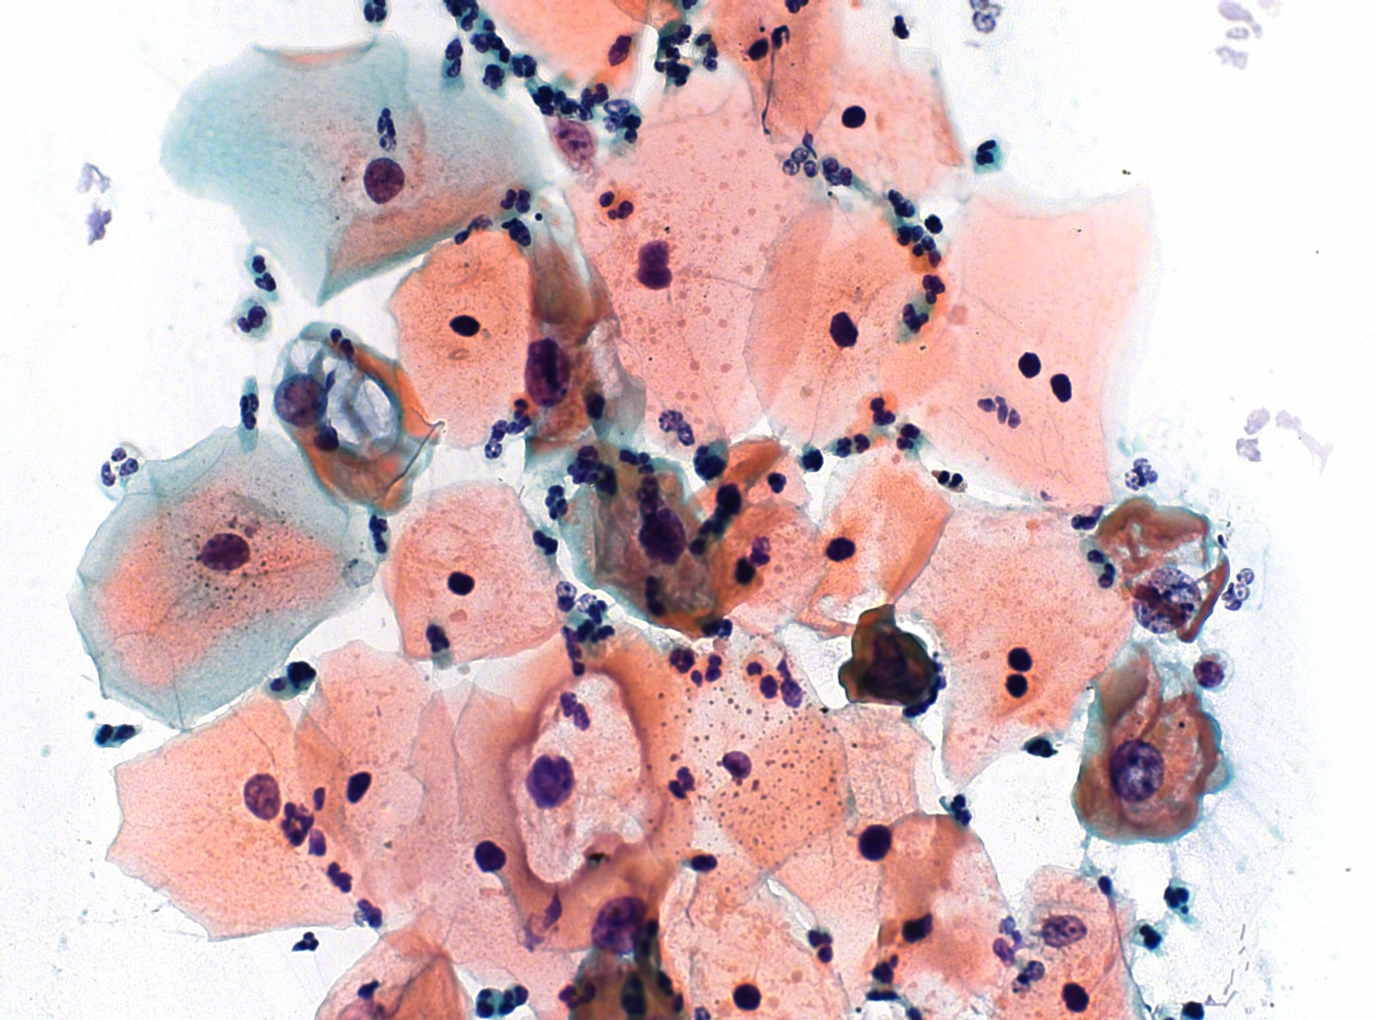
Papanicolaou-stained cervical smear at high power.
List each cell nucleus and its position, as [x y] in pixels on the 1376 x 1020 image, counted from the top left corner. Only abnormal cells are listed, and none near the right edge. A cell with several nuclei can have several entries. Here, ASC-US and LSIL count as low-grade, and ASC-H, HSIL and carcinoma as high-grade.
Low-grade at [544 370]
Low-grade at [302 401]
Low-grade at [662 535]
Low-grade at [1165 602]
Low-grade at [1137 770]
Low-grade at [550 780]
Low-grade at [617 925]
Highest grade among these cells: low-grade (ASC-US or LSIL).